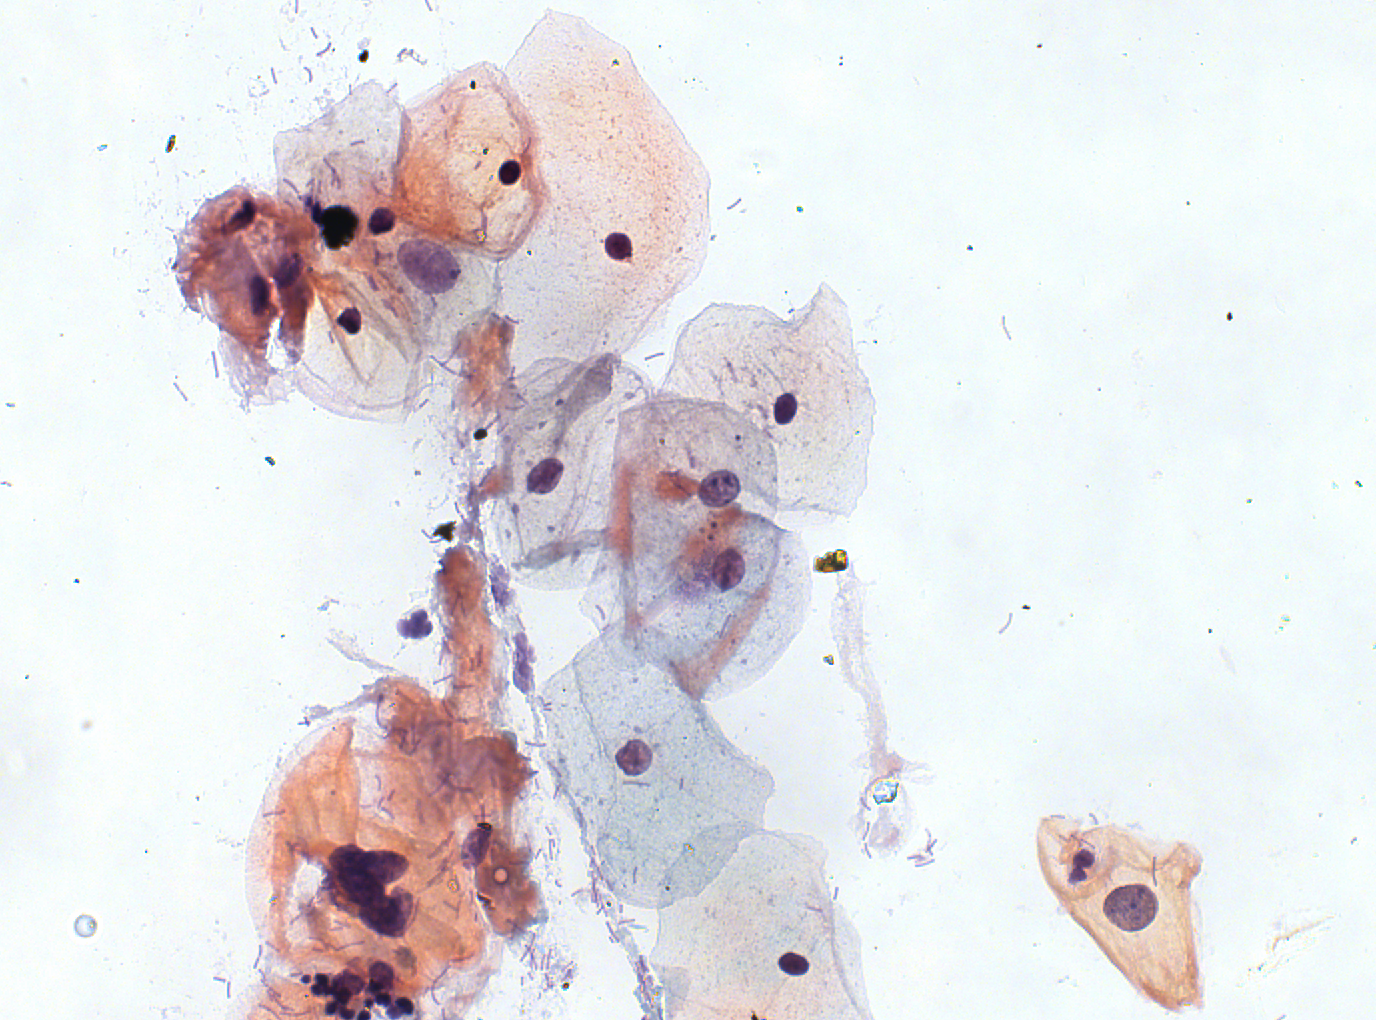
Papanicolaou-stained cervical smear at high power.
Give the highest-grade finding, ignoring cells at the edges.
Low-grade range, ASC-US to LSIL.
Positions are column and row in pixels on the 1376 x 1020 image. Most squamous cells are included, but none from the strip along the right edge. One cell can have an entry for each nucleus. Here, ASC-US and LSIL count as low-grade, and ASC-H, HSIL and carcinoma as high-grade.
Low-grade (ASC-US or LSIL): column 429, row 262; column 375, row 856; column 350, row 859; column 364, row 885; column 1134, row 905; column 388, row 917
Negative (NILM): column 506, row 167; column 375, row 214; column 609, row 244; column 290, row 271; column 263, row 287; column 345, row 317; column 785, row 396; column 554, row 473; column 708, row 488; column 728, row 569; column 629, row 755; column 477, row 836; column 797, row 962